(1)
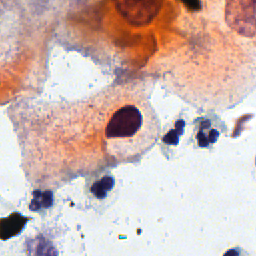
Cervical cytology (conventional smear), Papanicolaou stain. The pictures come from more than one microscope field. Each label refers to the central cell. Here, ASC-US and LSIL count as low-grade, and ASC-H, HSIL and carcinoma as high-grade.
Low-grade range, ASC-US to LSIL.
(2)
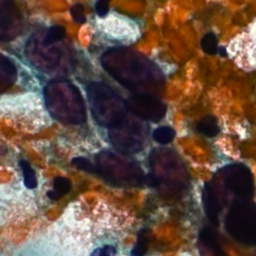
Classified as high-grade range, ASC-H to squamous cell carcinoma.
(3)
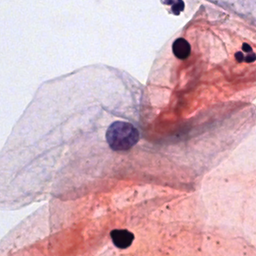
Classified as negative for intraepithelial lesion or malignancy (NILM).
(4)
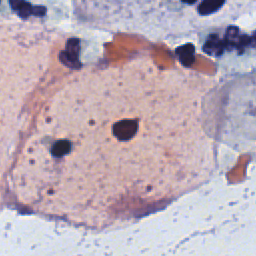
Read as negative for intraepithelial lesion or malignancy (NILM).
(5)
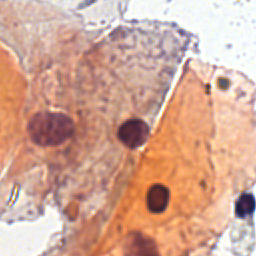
Read as negative for intraepithelial lesion or malignancy (NILM).
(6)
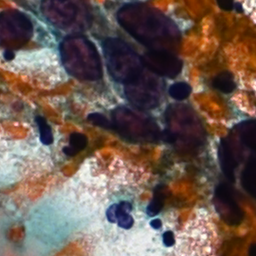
Seen here: high-grade range, ASC-H to squamous cell carcinoma.